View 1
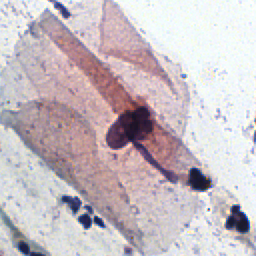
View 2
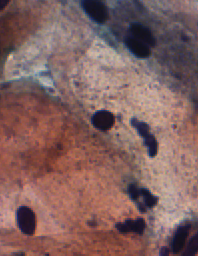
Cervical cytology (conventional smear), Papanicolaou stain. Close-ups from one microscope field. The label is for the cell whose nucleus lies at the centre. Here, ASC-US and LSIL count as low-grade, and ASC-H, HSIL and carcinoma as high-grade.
View 1: negative (NILM)
View 2: negative (NILM)